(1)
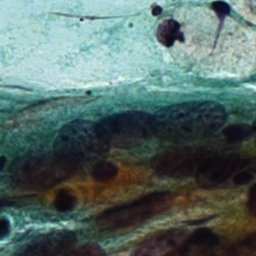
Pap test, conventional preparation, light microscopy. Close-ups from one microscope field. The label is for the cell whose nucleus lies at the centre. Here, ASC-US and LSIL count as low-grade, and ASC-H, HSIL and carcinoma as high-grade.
Classified as high-grade (ASC-H or worse).
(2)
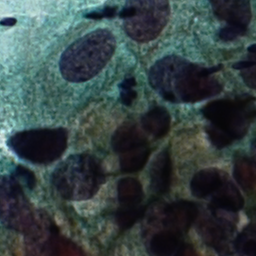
Classified as high-grade (ASC-H or worse).
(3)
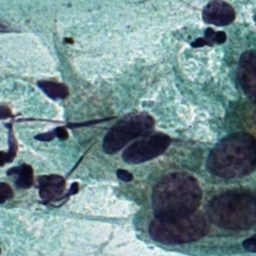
Seen here: high-grade (ASC-H or worse).